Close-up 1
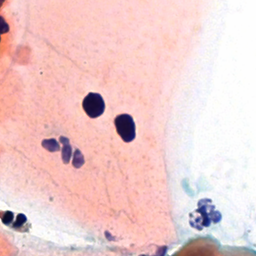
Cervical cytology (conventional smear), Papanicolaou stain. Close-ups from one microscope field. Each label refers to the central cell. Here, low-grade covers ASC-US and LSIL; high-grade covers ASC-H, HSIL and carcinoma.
Grade: negative for intraepithelial lesion or malignancy (NILM)
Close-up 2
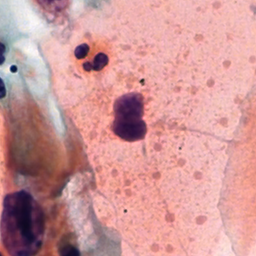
Grade: negative for intraepithelial lesion or malignancy (NILM)
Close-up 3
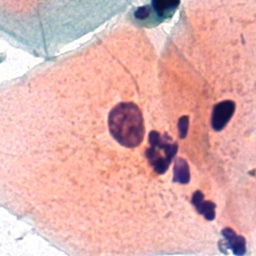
Grade: negative for intraepithelial lesion or malignancy (NILM)